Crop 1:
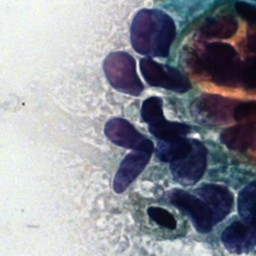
Papanicolaou-stained cervical smear at high power.
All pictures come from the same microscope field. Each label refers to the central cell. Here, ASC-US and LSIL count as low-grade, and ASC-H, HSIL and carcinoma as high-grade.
Seen here: high-grade squamous abnormality (ASC-H, HSIL or carcinoma).
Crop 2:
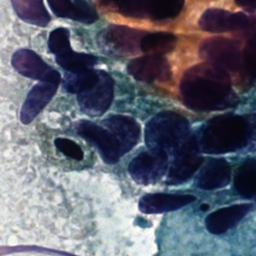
High-grade squamous abnormality (ASC-H, HSIL or carcinoma).
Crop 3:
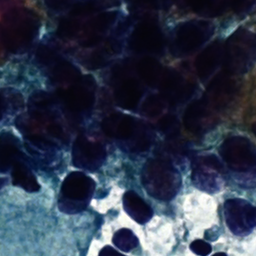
Seen here: high-grade squamous abnormality (ASC-H, HSIL or carcinoma).
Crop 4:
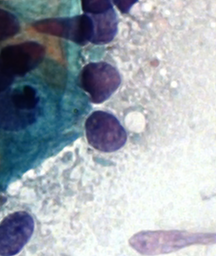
Read as high-grade squamous abnormality (ASC-H, HSIL or carcinoma).
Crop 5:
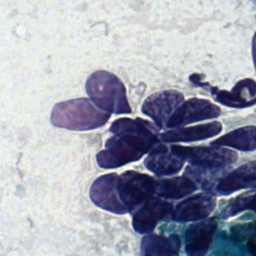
Read as high-grade squamous abnormality (ASC-H, HSIL or carcinoma).